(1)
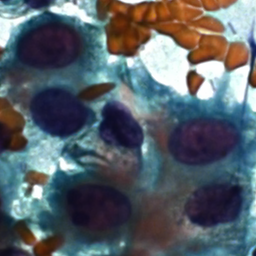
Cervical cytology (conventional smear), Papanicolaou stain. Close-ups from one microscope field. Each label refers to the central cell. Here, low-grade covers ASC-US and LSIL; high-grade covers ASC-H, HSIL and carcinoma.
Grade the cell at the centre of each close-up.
Interpretation: high-grade.
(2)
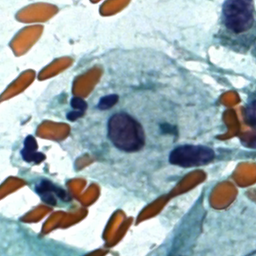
Classified as negative (NILM).
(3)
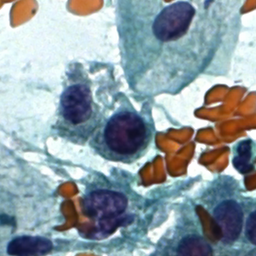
Negative (NILM).
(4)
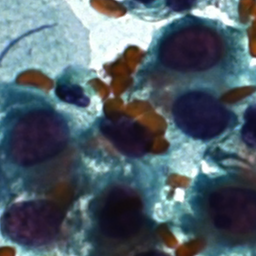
High-grade.
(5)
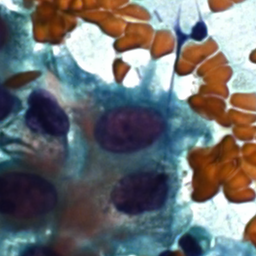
Interpretation: high-grade.